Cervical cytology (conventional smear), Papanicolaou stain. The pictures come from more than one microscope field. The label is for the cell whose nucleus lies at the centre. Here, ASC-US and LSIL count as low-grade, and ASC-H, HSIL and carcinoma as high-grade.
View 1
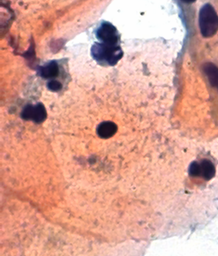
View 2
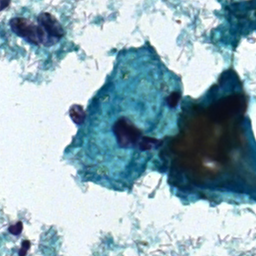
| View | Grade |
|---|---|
| 1 | NILM |
| 2 | NILM |